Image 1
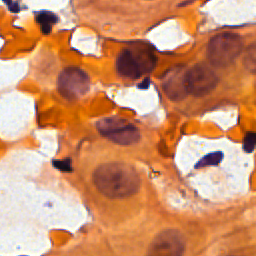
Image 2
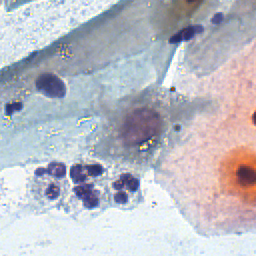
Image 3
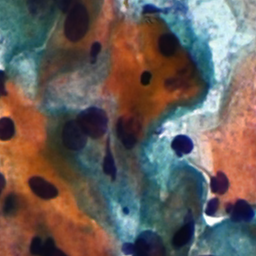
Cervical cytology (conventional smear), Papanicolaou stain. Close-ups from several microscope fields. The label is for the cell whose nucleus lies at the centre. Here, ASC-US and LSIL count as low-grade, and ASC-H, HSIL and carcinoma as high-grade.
Image 1: NILM
Image 2: NILM
Image 3: NILM